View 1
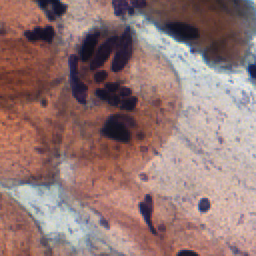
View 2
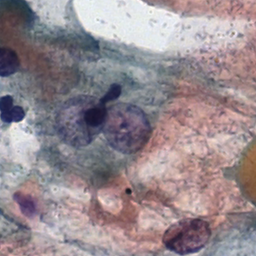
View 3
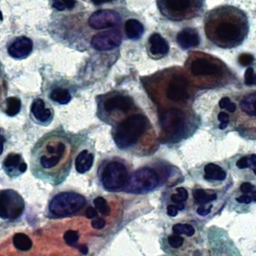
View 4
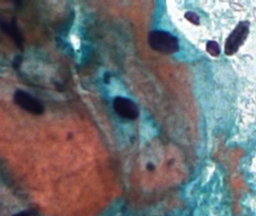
Conventional Pap smear, Papanicolaou stain, 40x objective.
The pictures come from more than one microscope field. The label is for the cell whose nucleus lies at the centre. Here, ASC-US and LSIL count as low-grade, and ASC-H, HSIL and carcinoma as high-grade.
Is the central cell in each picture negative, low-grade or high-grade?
View 1: negative for intraepithelial lesion or malignancy (NILM)
View 2: low-grade
View 3: high-grade range, ASC-H to squamous cell carcinoma
View 4: negative for intraepithelial lesion or malignancy (NILM)